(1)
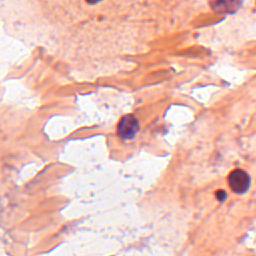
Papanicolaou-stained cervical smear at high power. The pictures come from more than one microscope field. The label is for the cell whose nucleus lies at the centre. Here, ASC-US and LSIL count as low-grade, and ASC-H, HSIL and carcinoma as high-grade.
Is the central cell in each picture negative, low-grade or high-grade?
Negative (NILM).
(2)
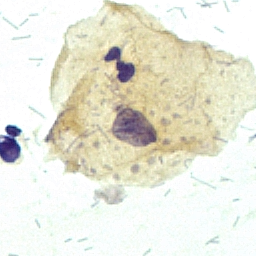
Seen here: negative (NILM).
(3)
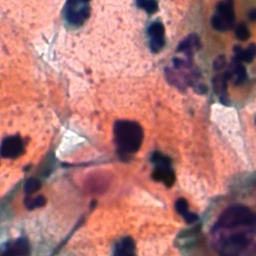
Classified as negative (NILM).
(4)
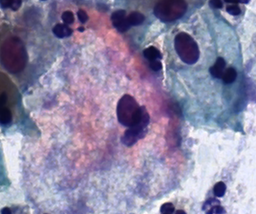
Read as negative (NILM).
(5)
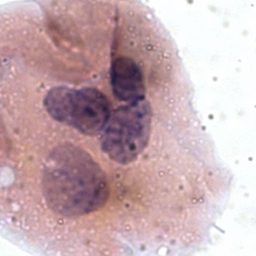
Low-grade (ASC-US or LSIL).
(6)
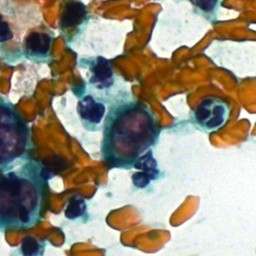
Read as high-grade (ASC-H or worse).